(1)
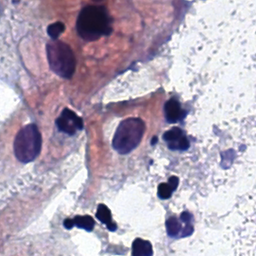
Pap test, conventional preparation, light microscopy.
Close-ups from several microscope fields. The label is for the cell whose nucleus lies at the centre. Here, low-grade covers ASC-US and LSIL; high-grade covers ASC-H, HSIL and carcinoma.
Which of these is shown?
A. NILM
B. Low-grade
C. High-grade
A. NILM
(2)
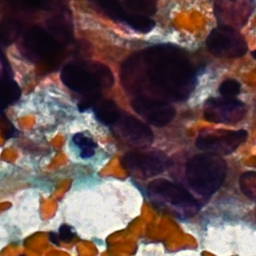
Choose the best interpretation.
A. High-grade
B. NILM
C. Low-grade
A. High-grade
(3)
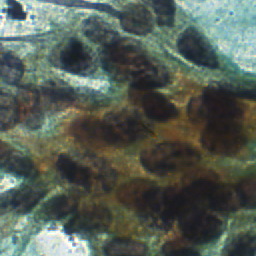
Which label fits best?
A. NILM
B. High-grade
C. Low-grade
B. High-grade